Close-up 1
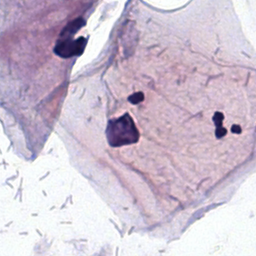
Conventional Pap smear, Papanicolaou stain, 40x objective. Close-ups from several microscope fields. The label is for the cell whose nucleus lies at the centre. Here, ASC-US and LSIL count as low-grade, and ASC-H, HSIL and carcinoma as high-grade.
Classified as negative for intraepithelial lesion or malignancy (NILM).
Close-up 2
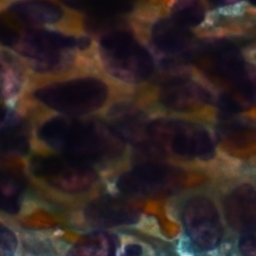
High-grade.
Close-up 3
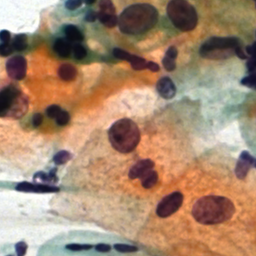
Negative for intraepithelial lesion or malignancy (NILM).
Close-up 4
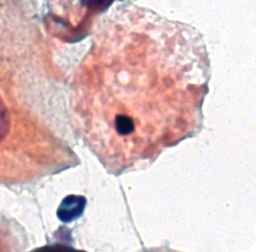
Seen here: negative for intraepithelial lesion or malignancy (NILM).
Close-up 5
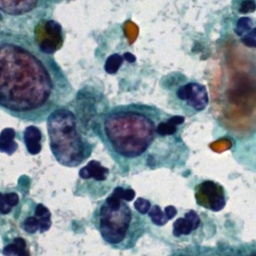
Read as high-grade.